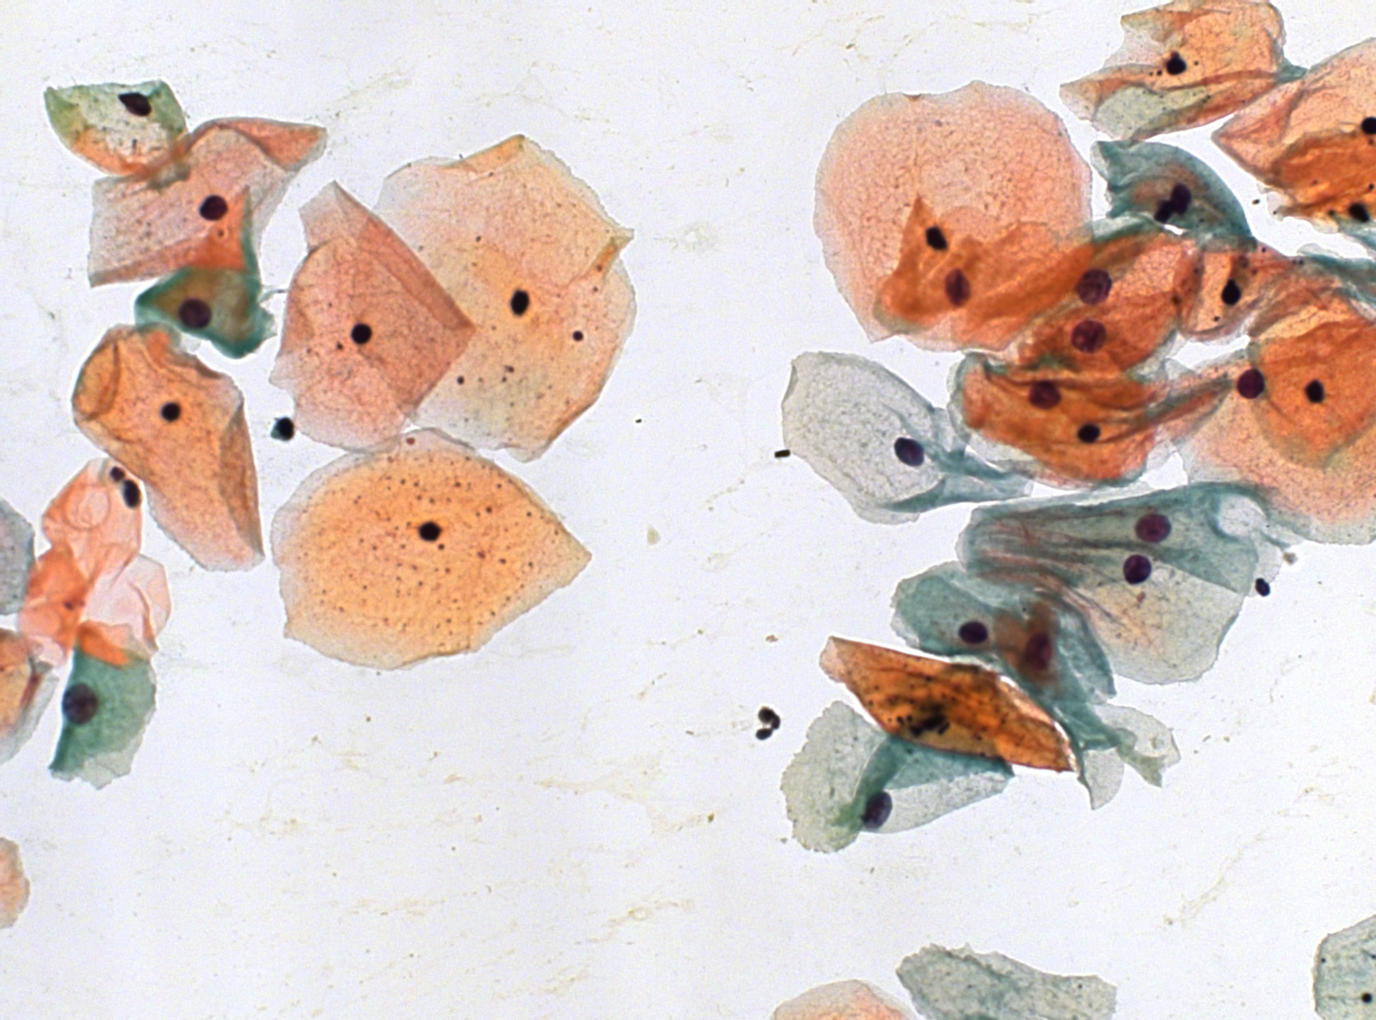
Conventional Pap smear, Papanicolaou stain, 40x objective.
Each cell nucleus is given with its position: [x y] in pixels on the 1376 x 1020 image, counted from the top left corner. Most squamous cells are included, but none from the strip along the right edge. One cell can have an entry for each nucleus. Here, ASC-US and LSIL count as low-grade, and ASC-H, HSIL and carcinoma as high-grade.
1. NILM: [1180 60]
2. NILM: [135 102]
3. NILM: [1179 194]
4. NILM: [205 203]
5. NILM: [938 239]
6. NILM: [1093 282]
7. NILM: [964 290]
8. NILM: [1227 297]
9. NILM: [518 307]
10. NILM: [200 315]
11. NILM: [367 329]
12. NILM: [1084 338]
13. NILM: [1251 380]
14. NILM: [1047 390]
15. NILM: [169 418]
16. NILM: [1092 427]
17. NILM: [917 445]
18. NILM: [1152 506]
19. NILM: [430 524]
20. NILM: [1140 571]
21. NILM: [980 630]
22. NILM: [1048 650]
23. NILM: [79 701]
24. NILM: [884 806]
Most severe finding listed: negative (NILM).